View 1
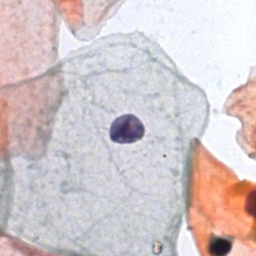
Cervical cytology (conventional smear), Papanicolaou stain.
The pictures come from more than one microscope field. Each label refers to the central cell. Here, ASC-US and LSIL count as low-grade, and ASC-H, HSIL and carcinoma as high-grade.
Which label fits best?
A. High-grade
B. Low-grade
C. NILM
C. NILM
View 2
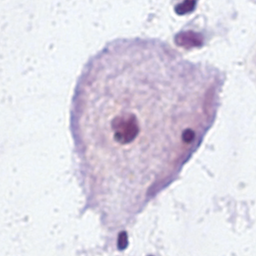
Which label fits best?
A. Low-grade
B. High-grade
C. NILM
C. NILM